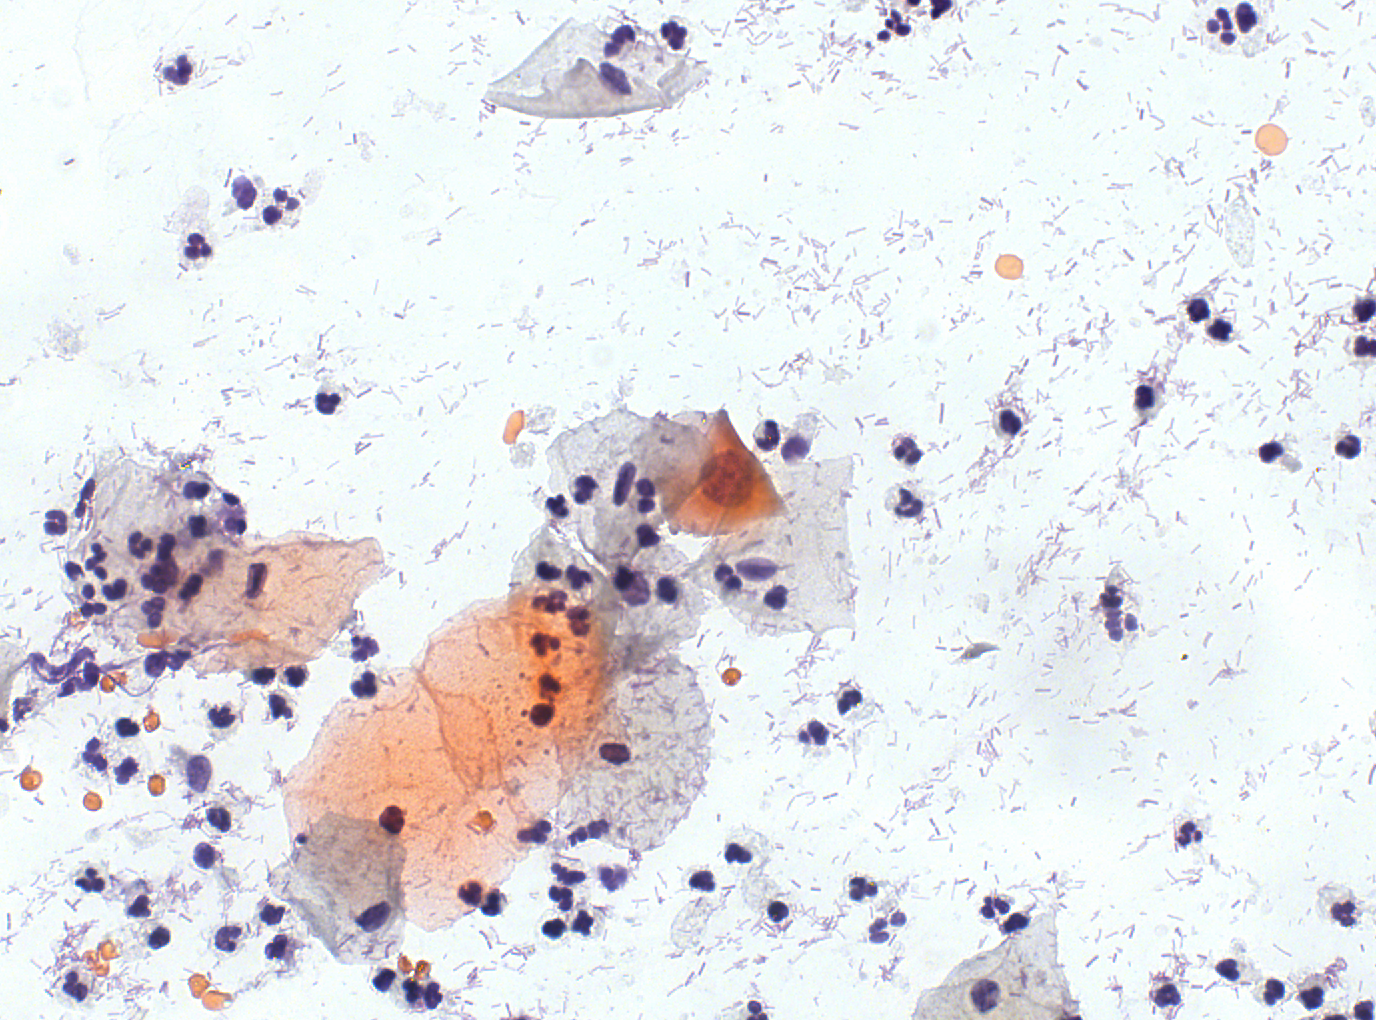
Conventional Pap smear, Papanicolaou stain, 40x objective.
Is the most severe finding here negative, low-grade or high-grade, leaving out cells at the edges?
Low-grade (ASC-US or LSIL).
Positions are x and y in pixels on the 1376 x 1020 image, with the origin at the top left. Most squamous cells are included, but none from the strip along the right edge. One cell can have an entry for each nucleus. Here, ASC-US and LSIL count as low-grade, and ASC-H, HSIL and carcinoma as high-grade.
NILM at x=614, y=70
NILM at x=622, y=473
Low-grade at x=728, y=480
NILM at x=169, y=565
NILM at x=765, y=565
NILM at x=255, y=572
NILM at x=630, y=589
NILM at x=544, y=709
NILM at x=613, y=745
NILM at x=390, y=817
NILM at x=374, y=916
NILM at x=985, y=982